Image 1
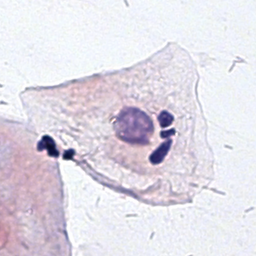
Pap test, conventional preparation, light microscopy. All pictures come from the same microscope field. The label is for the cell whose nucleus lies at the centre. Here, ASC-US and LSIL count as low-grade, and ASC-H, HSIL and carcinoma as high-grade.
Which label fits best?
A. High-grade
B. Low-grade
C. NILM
C. NILM
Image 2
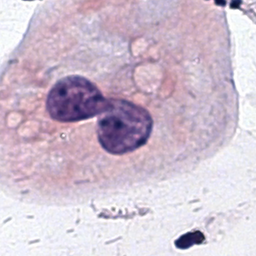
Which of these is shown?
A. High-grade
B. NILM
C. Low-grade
C. Low-grade
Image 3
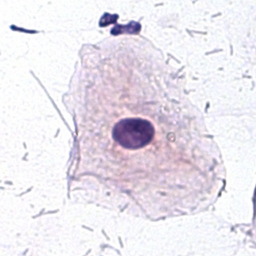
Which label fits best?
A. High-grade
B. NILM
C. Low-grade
B. NILM